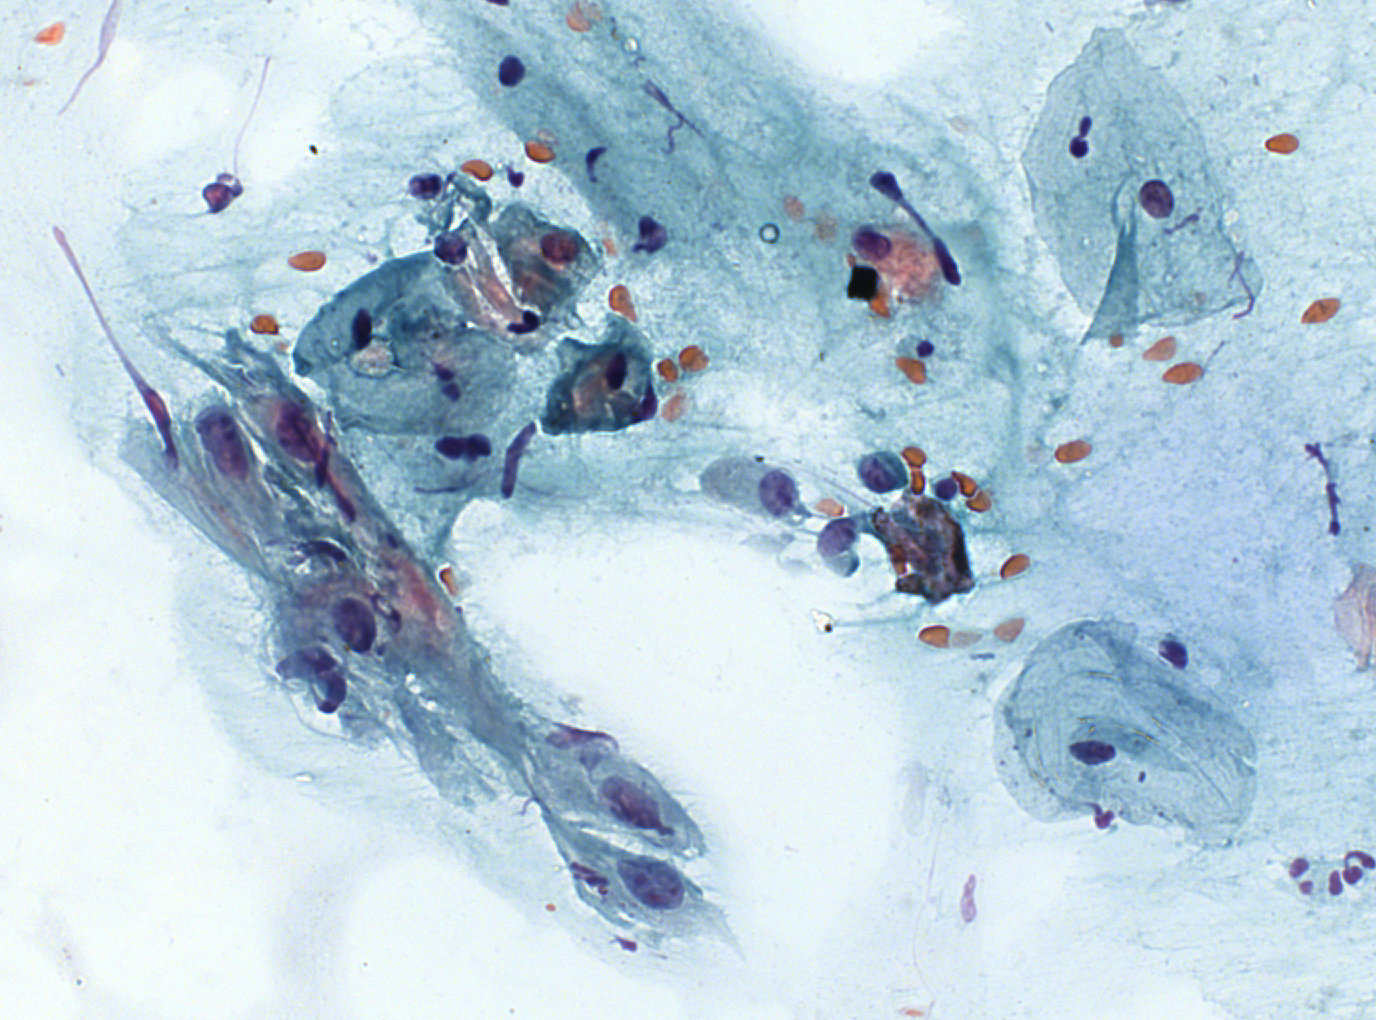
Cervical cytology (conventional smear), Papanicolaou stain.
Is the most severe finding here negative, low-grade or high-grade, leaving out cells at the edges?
Atypical or low-grade squamous change (ASC-US or LSIL).
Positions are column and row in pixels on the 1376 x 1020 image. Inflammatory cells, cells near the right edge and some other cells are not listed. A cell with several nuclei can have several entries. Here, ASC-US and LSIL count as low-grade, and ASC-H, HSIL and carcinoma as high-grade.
Low-grade (ASC-US or LSIL): column 303, row 430; column 230, row 440; column 360, row 628; column 322, row 680; column 635, row 800; column 653, row 874
NILM: column 1159, row 186; column 462, row 249; column 884, row 249; column 555, row 256; column 354, row 329; column 627, row 365; column 890, row 465; column 793, row 496; column 847, row 538; column 1085, row 752
Listed nuclei by grade: 10 NILM and 6 low-grade.